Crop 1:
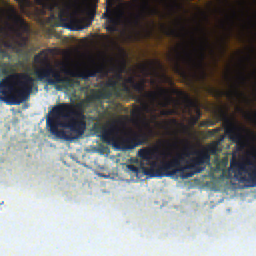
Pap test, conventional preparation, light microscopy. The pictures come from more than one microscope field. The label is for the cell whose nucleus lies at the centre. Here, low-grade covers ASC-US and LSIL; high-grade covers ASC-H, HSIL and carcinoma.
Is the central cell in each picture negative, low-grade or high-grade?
Seen here: high-grade.
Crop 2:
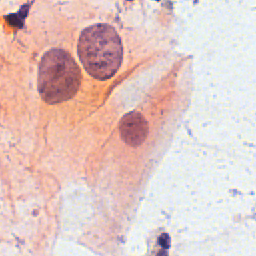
Classified as NILM.
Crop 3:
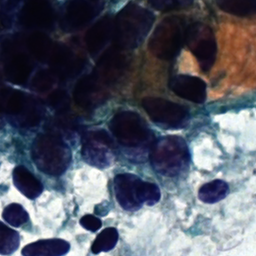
High-grade.
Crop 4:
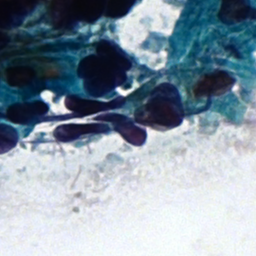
Classified as high-grade.